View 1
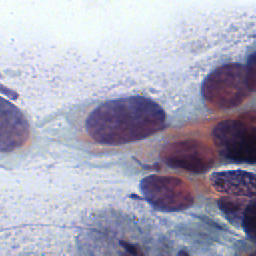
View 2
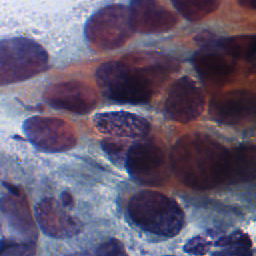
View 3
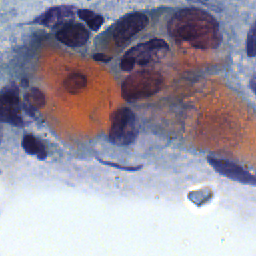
Conventional Pap smear, Papanicolaou stain, 40x objective.
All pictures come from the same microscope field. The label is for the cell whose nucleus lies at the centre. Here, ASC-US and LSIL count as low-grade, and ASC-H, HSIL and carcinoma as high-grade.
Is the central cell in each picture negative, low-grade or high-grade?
View 1: high-grade squamous abnormality (ASC-H, HSIL or carcinoma)
View 2: high-grade squamous abnormality (ASC-H, HSIL or carcinoma)
View 3: negative (NILM)